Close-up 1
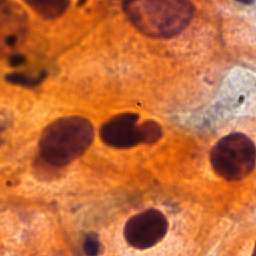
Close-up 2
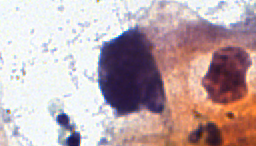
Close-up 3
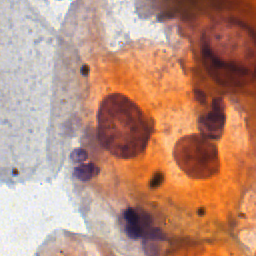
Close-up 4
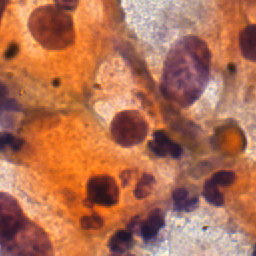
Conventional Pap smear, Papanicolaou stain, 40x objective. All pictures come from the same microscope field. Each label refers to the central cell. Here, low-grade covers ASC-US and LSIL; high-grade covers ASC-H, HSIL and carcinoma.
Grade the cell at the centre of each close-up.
Close-up 1: atypical or low-grade squamous change (ASC-US or LSIL)
Close-up 2: atypical or low-grade squamous change (ASC-US or LSIL)
Close-up 3: atypical or low-grade squamous change (ASC-US or LSIL)
Close-up 4: negative (NILM)